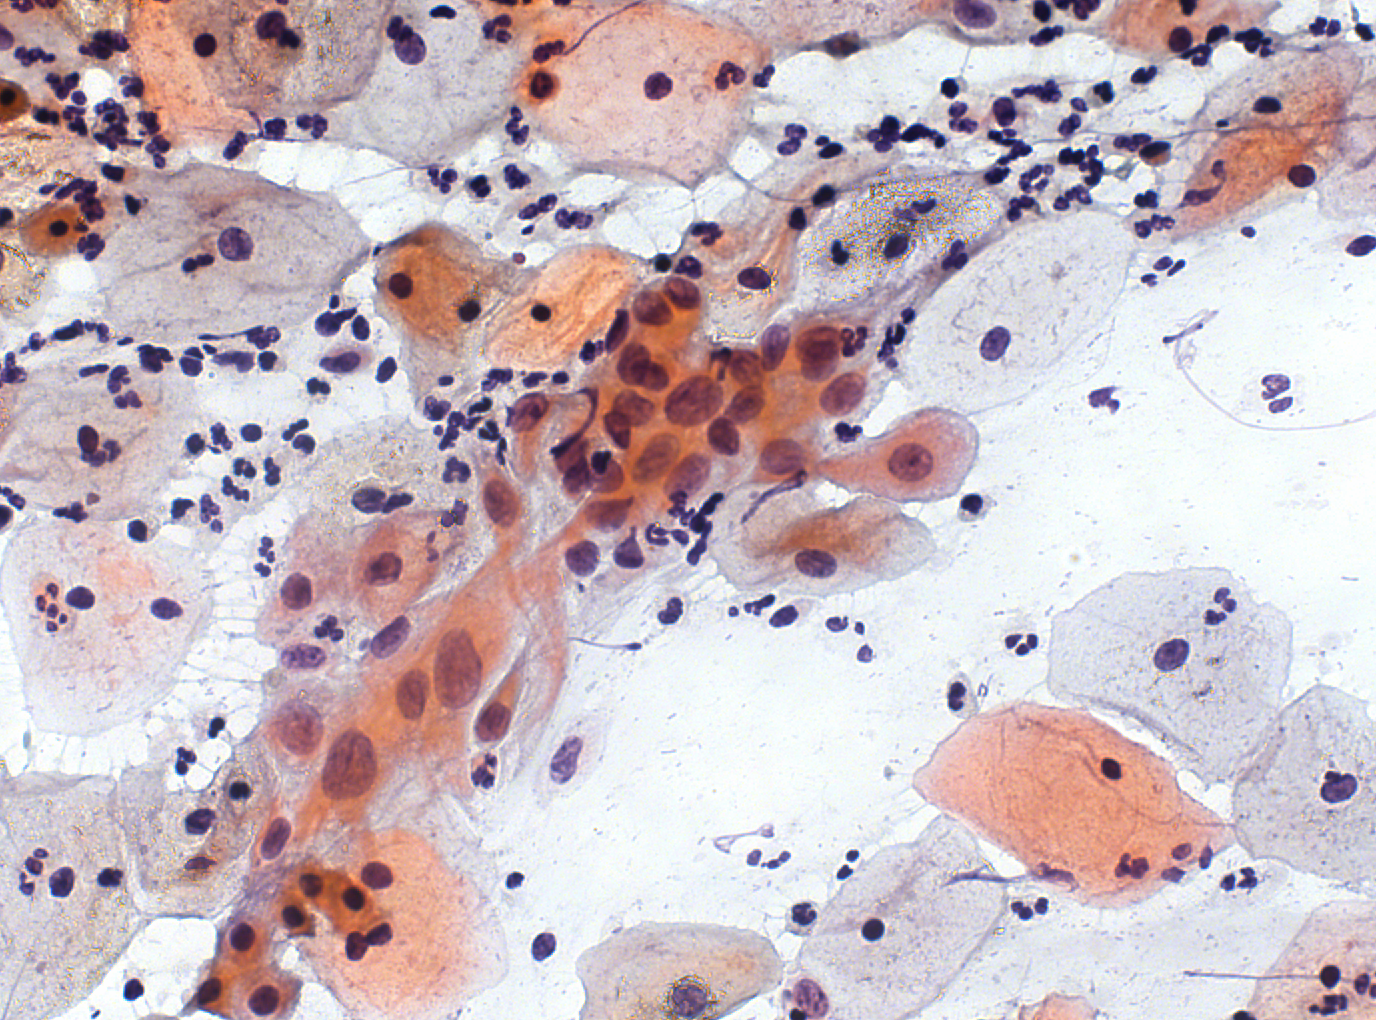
Papanicolaou-stained cervical smear at high power.
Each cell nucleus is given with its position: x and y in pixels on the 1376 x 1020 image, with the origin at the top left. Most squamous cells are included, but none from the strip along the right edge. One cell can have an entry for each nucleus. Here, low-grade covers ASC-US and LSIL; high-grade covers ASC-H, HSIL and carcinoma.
Atypical or low-grade squamous change (ASC-US or LSIL): x=693, y=398; x=456, y=677; x=298, y=724; x=342, y=773
Negative for intraepithelial lesion or malignancy (NILM): x=974, y=11; x=275, y=22; x=1183, y=40; x=203, y=44; x=415, y=44; x=665, y=82; x=8, y=100; x=899, y=247; x=237, y=253; x=753, y=275; x=402, y=287; x=678, y=296; x=659, y=304; x=545, y=308; x=765, y=337; x=822, y=340; x=996, y=346; x=632, y=359; x=824, y=365; x=651, y=370; x=845, y=388; x=750, y=410; x=635, y=413; x=531, y=418; x=621, y=419; x=93, y=439; x=725, y=439; x=785, y=454; x=576, y=457; x=912, y=469; x=693, y=472; x=582, y=473; x=609, y=476; x=372, y=493; x=497, y=505; x=629, y=548; x=585, y=551; x=816, y=562; x=387, y=566; x=300, y=583; x=72, y=598; x=164, y=611; x=1173, y=644; x=413, y=696; x=1107, y=765; x=198, y=815; x=275, y=848; x=69, y=875; x=384, y=876; x=317, y=884; x=353, y=899; x=882, y=926; x=297, y=930; x=249, y=936; x=384, y=941; x=354, y=947; x=266, y=996; x=810, y=998; x=686, y=1002
Most severe finding listed: low-grade (ASC-US or LSIL).